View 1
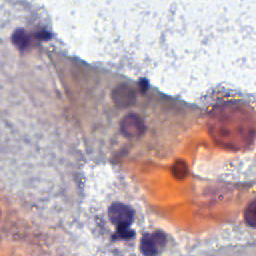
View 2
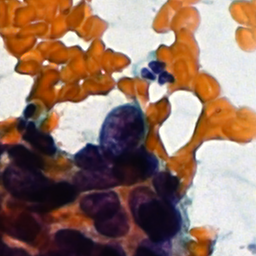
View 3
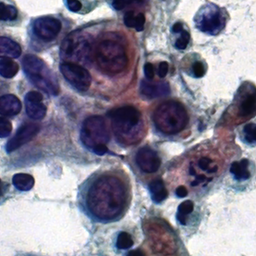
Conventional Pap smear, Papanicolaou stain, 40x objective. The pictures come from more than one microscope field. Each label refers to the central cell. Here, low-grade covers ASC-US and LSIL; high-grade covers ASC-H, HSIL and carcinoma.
View 1: negative for intraepithelial lesion or malignancy (NILM)
View 2: high-grade squamous abnormality (ASC-H, HSIL or carcinoma)
View 3: high-grade squamous abnormality (ASC-H, HSIL or carcinoma)